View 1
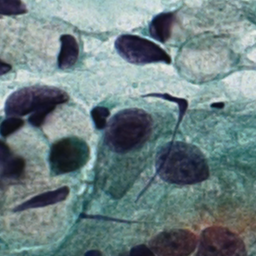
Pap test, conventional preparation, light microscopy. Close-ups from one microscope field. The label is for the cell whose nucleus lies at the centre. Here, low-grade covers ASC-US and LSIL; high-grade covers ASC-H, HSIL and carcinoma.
Low-grade range, ASC-US to LSIL.
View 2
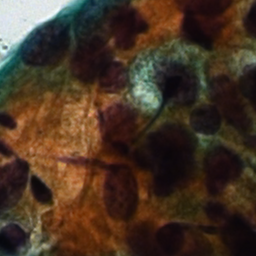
Classified as high-grade range, ASC-H to squamous cell carcinoma.